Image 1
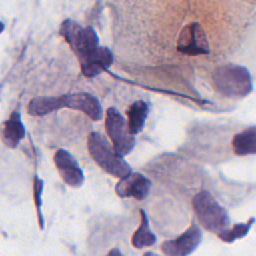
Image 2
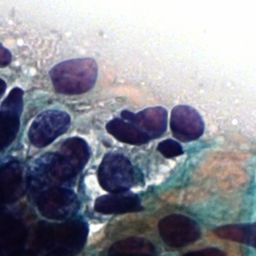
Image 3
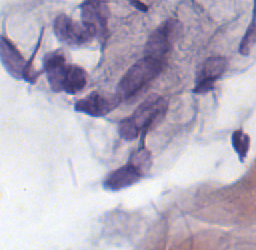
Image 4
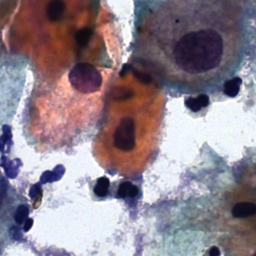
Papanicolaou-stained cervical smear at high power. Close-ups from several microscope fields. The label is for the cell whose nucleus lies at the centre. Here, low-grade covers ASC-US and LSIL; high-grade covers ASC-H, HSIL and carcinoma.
Image 1: NILM
Image 2: high-grade
Image 3: NILM
Image 4: NILM